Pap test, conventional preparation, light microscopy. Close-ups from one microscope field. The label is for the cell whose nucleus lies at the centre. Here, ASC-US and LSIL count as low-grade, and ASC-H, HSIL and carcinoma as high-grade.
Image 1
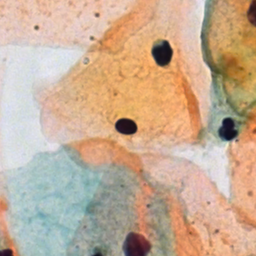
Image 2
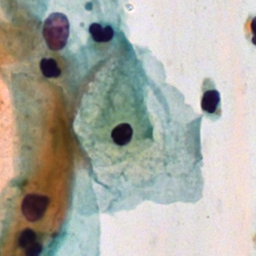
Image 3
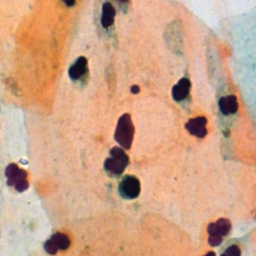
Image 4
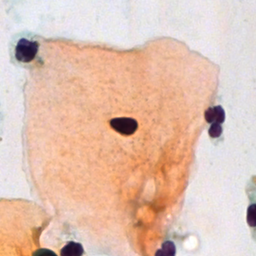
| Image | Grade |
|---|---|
| 1 | negative for intraepithelial lesion or malignancy (NILM) |
| 2 | negative for intraepithelial lesion or malignancy (NILM) |
| 3 | negative for intraepithelial lesion or malignancy (NILM) |
| 4 | negative for intraepithelial lesion or malignancy (NILM) |